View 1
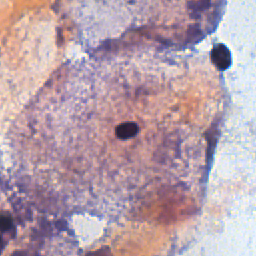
Conventional Pap smear, Papanicolaou stain, 40x objective.
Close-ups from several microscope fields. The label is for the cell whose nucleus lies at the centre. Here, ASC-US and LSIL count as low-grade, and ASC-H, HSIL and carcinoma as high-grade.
Interpretation: negative for intraepithelial lesion or malignancy (NILM).
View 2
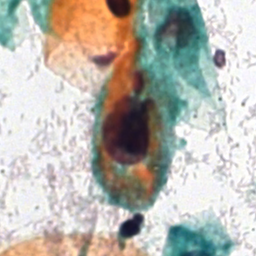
Read as atypical or low-grade squamous change (ASC-US or LSIL).
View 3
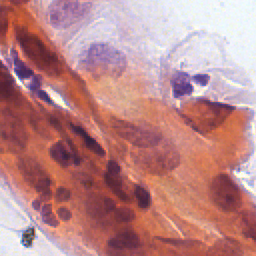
Interpretation: atypical or low-grade squamous change (ASC-US or LSIL).